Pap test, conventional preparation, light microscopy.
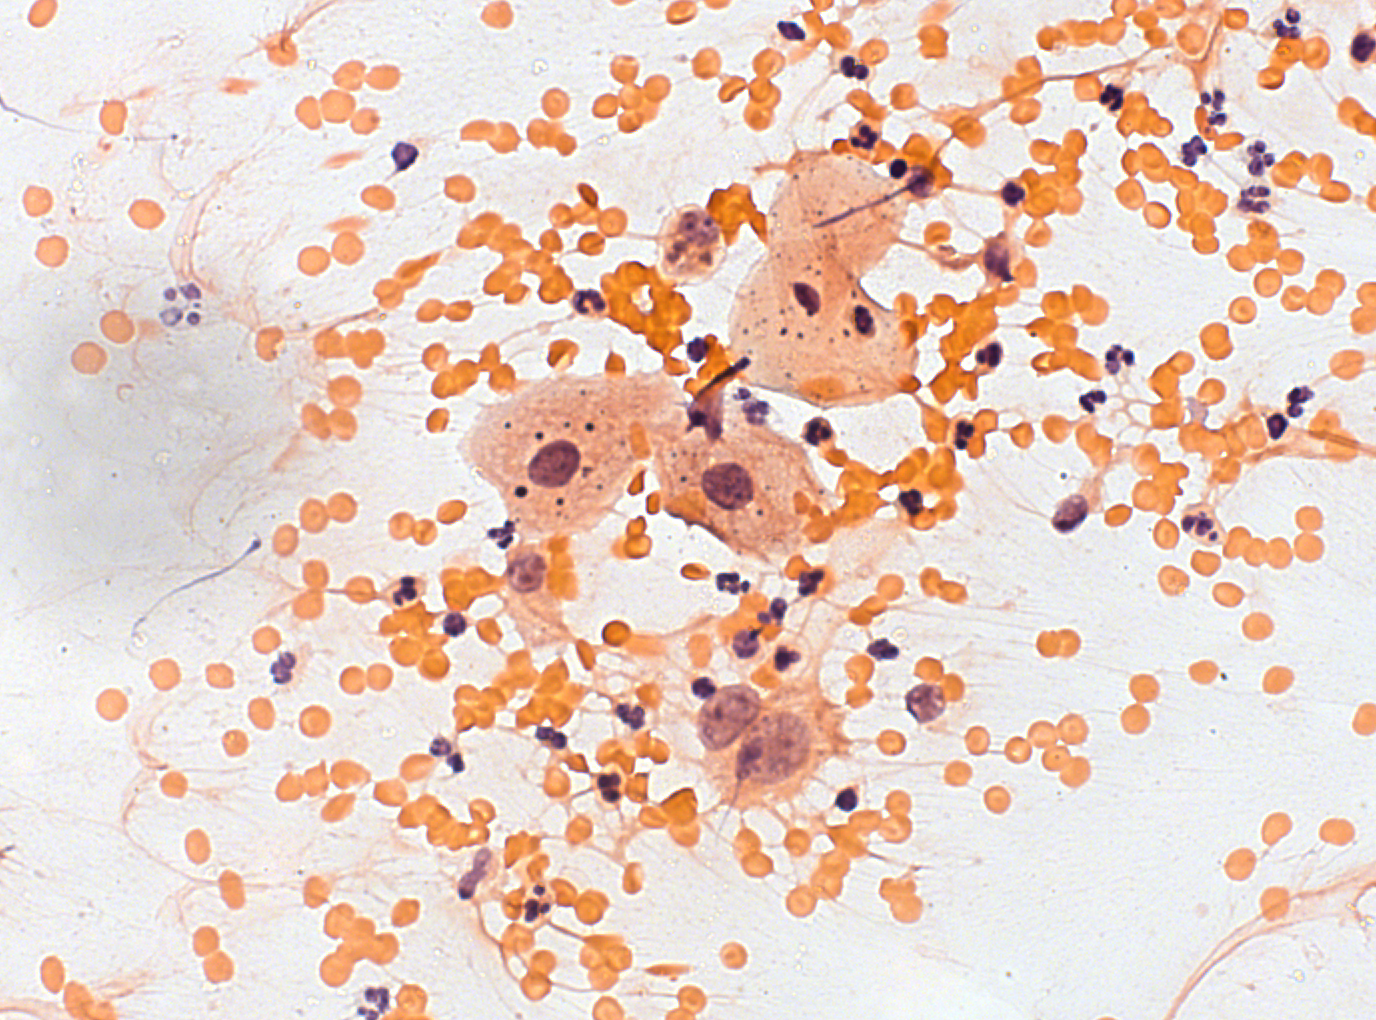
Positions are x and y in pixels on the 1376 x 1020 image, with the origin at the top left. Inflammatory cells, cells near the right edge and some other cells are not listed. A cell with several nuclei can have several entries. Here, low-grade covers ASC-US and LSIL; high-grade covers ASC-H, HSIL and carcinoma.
Low-grade (ASC-US or LSIL): x=563, y=467; x=735, y=487; x=723, y=704; x=782, y=749
Negative (NILM): x=807, y=292; x=520, y=576
Listed nuclei by grade: 4 low-grade and 2 NILM.
Most severe finding listed: low-grade (ASC-US or LSIL).